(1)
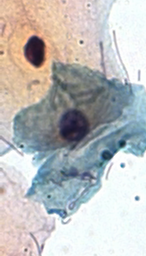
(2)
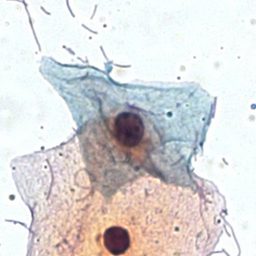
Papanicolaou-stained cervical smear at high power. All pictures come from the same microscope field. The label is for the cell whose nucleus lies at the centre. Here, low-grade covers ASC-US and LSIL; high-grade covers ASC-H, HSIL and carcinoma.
Image 1: negative for intraepithelial lesion or malignancy (NILM)
Image 2: negative for intraepithelial lesion or malignancy (NILM)